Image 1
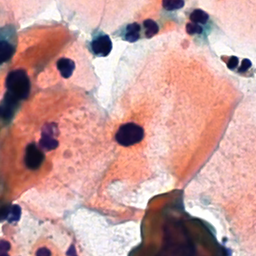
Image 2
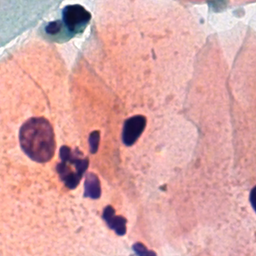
Papanicolaou-stained cervical smear at high power.
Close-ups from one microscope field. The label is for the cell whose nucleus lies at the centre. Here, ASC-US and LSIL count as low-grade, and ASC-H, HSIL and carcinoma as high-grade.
{"image_1": "NILM", "image_2": "NILM"}